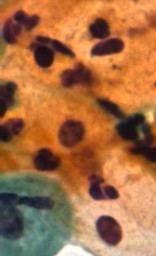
Conventional Pap smear, Papanicolaou stain, 40x objective.
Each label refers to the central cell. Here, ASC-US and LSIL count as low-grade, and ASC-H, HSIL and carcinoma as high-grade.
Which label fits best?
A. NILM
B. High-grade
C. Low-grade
A. NILM